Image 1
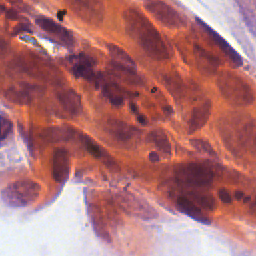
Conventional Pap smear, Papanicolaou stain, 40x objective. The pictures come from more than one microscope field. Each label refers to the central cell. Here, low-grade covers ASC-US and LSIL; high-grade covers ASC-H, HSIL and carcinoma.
{"grade": "low-grade"}
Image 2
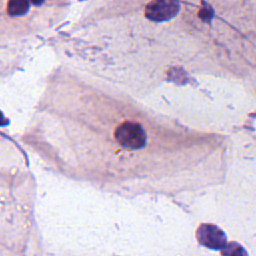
{"grade": "NILM"}